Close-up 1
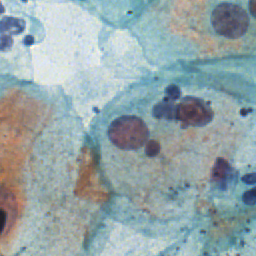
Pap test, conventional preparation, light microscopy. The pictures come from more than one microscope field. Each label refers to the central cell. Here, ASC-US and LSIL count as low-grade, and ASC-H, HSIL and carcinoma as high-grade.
Read as negative (NILM).
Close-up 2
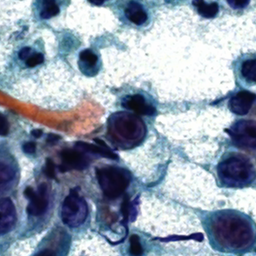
Read as high-grade squamous abnormality (ASC-H, HSIL or carcinoma).
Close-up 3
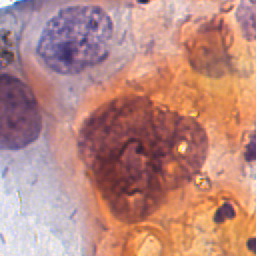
Classified as low-grade.
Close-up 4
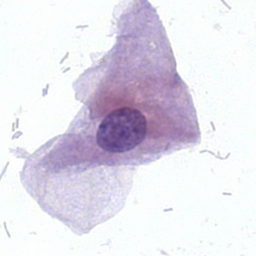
Interpretation: negative (NILM).
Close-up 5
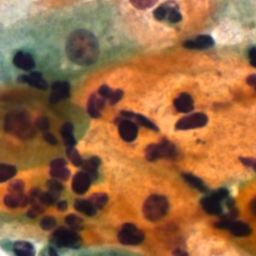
Negative (NILM).
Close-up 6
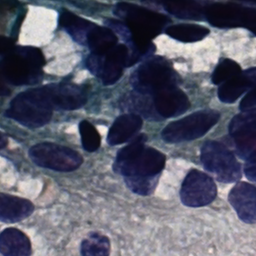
Seen here: high-grade squamous abnormality (ASC-H, HSIL or carcinoma).